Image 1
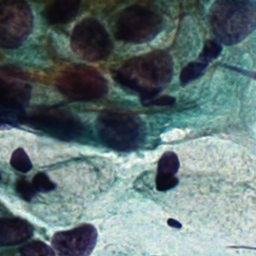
Conventional Pap smear, Papanicolaou stain, 40x objective.
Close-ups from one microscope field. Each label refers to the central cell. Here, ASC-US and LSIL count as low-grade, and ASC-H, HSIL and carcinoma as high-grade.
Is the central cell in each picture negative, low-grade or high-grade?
High-grade.
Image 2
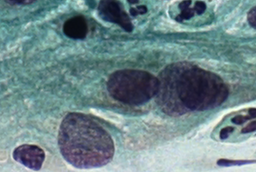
Read as atypical or low-grade squamous change (ASC-US or LSIL).